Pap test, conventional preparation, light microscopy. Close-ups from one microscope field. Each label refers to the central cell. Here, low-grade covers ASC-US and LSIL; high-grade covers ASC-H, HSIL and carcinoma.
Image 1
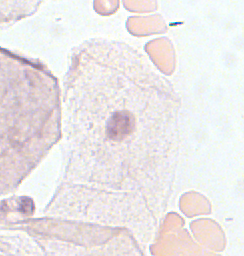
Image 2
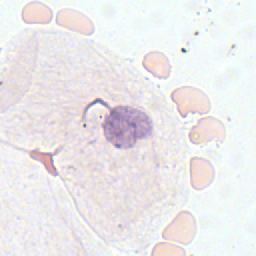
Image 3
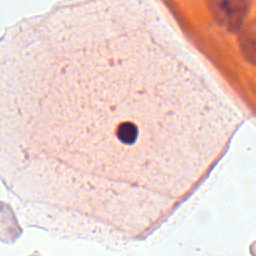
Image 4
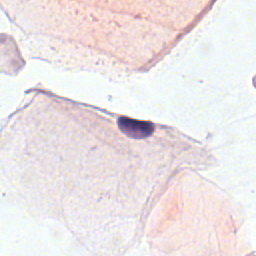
{"image_1": "NILM", "image_2": "NILM", "image_3": "NILM", "image_4": "NILM"}